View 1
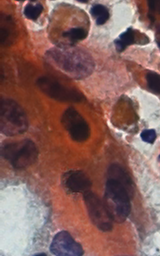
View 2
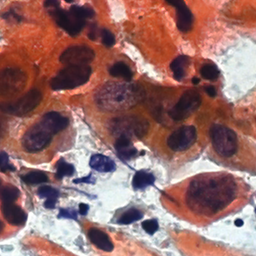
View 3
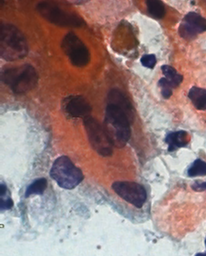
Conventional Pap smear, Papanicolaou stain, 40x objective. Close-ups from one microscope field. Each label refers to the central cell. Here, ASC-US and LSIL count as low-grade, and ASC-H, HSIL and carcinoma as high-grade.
View 1: low-grade
View 2: high-grade range, ASC-H to squamous cell carcinoma
View 3: low-grade